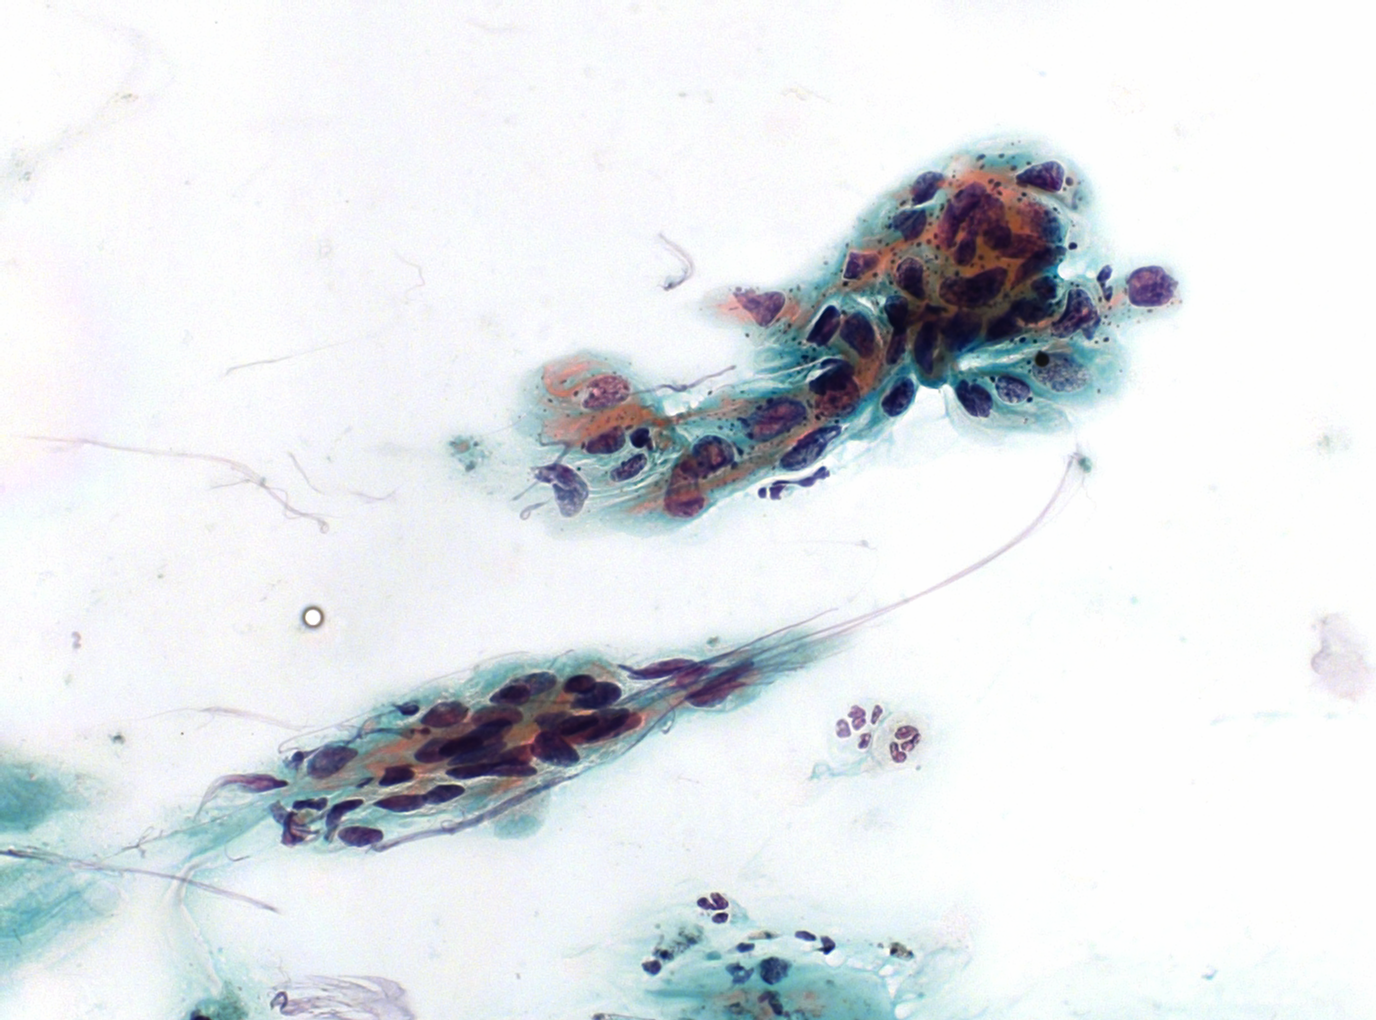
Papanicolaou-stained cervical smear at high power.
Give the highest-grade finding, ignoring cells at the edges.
High-grade range, ASC-H to squamous cell carcinoma.
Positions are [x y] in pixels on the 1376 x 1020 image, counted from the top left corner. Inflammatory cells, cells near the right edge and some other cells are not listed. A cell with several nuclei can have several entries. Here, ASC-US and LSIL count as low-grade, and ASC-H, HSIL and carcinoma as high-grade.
High-grade at [1047 177]
High-grade at [930 181]
High-grade at [964 191]
High-grade at [985 210]
High-grade at [914 219]
High-grade at [949 221]
High-grade at [1014 240]
High-grade at [970 245]
High-grade at [1038 255]
High-grade at [863 261]
High-grade at [1143 284]
High-grade at [975 290]
High-grade at [764 305]
High-grade at [1077 306]
High-grade at [1039 307]
High-grade at [830 322]
High-grade at [864 334]
High-grade at [902 342]
High-grade at [928 351]
High-grade at [1059 372]
High-grade at [1013 381]
High-grade at [600 385]
High-grade at [903 395]
High-grade at [979 396]
High-grade at [843 404]
High-grade at [775 419]
High-grade at [612 441]
High-grade at [809 446]
High-grade at [709 450]
High-grade at [634 467]
High-grade at [579 484]
High-grade at [685 484]
High-grade at [659 667]
High-grade at [688 679]
High-grade at [519 689]
High-grade at [593 691]
High-grade at [715 692]
High-grade at [457 711]
High-grade at [495 711]
High-grade at [603 727]
High-grade at [575 729]
High-grade at [434 746]
High-grade at [463 749]
High-grade at [554 749]
High-grade at [333 750]
High-grade at [474 765]
High-grade at [514 766]
High-grade at [393 771]
High-grade at [445 792]
High-grade at [404 799]
High-grade at [342 809]
High-grade at [293 825]
High-grade at [357 834]